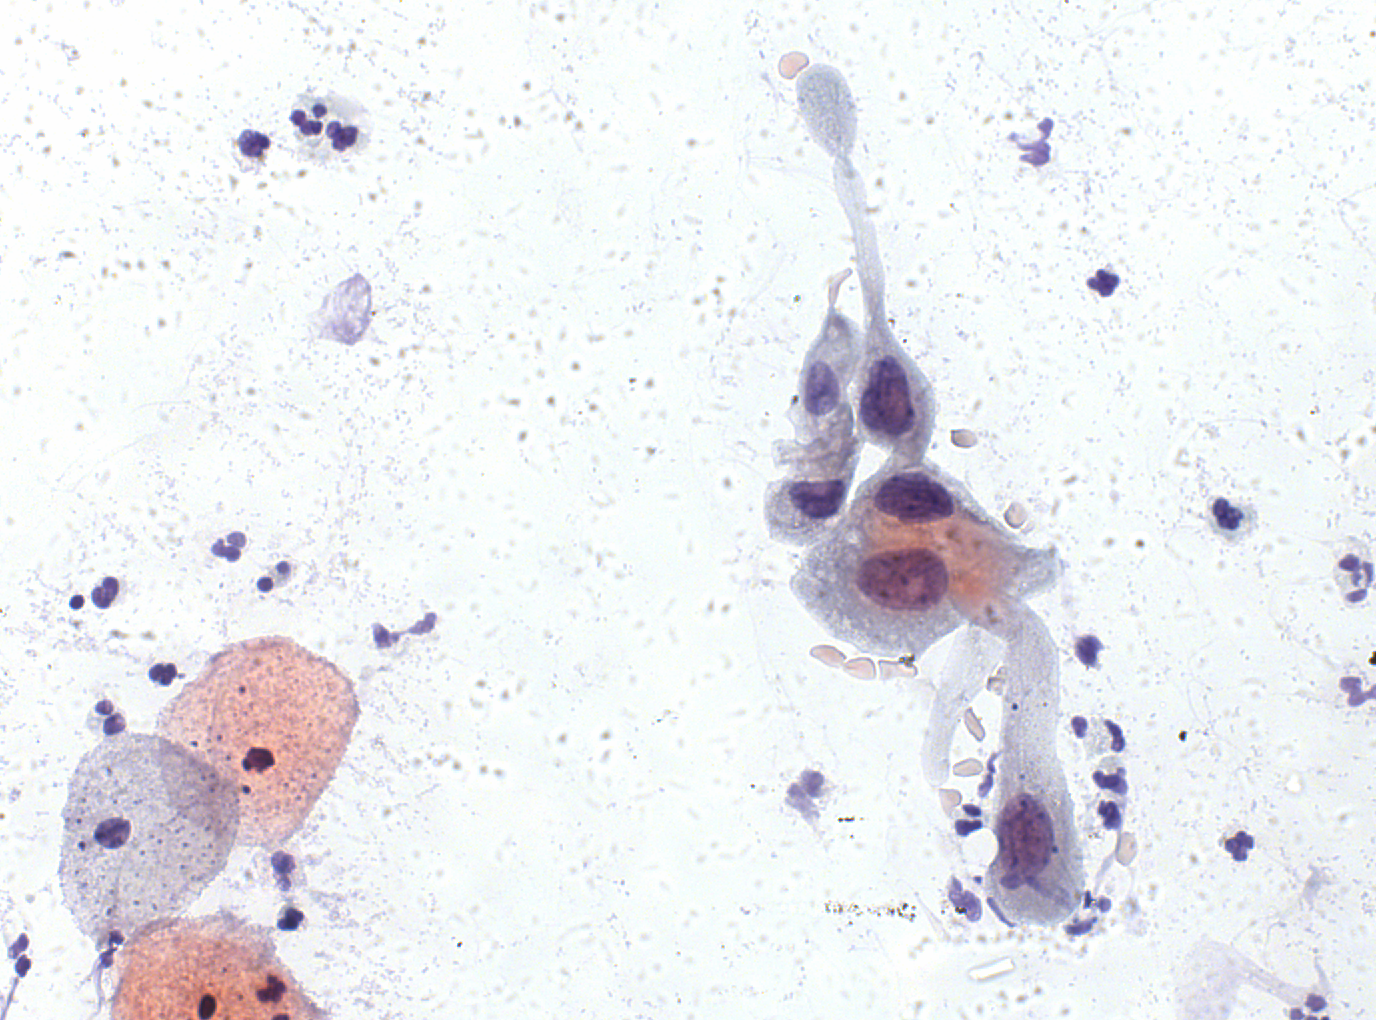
Conventional Pap smear, Papanicolaou stain, 40x objective.
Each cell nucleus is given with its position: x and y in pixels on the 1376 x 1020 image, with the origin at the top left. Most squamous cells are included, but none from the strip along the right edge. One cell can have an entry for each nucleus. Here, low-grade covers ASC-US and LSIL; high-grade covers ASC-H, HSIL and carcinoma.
Low-grade range, ASC-US to LSIL: x=823, y=391; x=885, y=401; x=822, y=502; x=920, y=505; x=917, y=579; x=1027, y=841
Negative for intraepithelial lesion or malignancy (NILM): x=257, y=751; x=124, y=830; x=213, y=994
Highest grade among these cells: low-grade (ASC-US or LSIL).